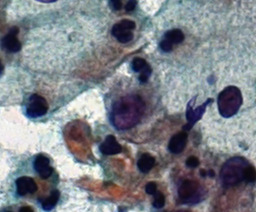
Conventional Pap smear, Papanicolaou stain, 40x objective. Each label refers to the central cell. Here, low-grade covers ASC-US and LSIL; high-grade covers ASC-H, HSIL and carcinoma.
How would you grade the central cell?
Atypical or low-grade squamous change (ASC-US or LSIL).